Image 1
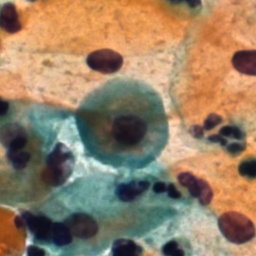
Pap test, conventional preparation, light microscopy.
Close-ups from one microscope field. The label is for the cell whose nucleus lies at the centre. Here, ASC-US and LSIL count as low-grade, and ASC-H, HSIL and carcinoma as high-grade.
Interpretation: NILM.
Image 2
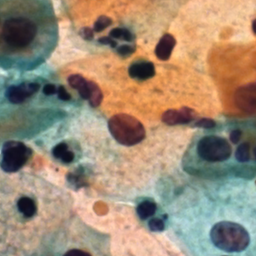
Interpretation: NILM.